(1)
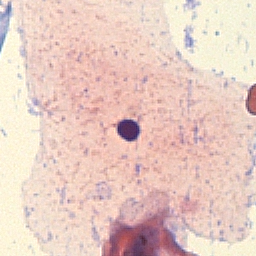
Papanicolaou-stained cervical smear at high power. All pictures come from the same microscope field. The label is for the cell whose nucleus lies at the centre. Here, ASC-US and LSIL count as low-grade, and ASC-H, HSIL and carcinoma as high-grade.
Negative for intraepithelial lesion or malignancy (NILM).
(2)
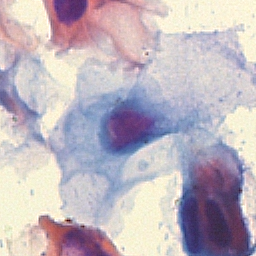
Read as low-grade range, ASC-US to LSIL.
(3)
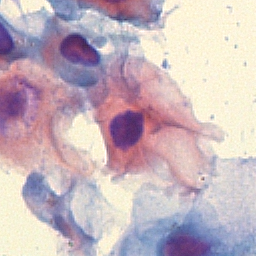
Interpretation: low-grade range, ASC-US to LSIL.